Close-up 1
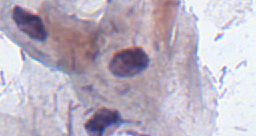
Papanicolaou-stained cervical smear at high power.
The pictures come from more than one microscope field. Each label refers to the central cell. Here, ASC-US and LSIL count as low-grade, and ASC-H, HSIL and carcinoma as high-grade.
{"grade": "NILM"}
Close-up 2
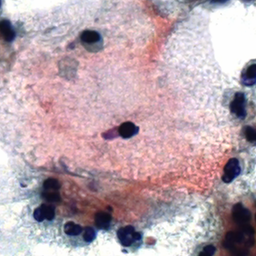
{"grade": "NILM"}
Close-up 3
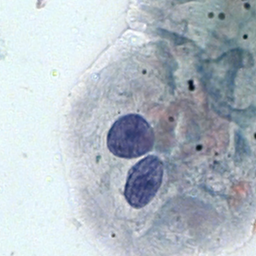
{"grade": "low-grade"}
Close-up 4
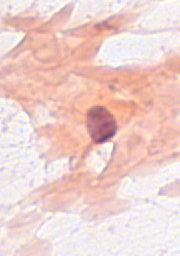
{"grade": "NILM"}
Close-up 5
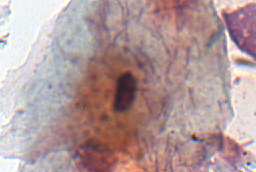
{"grade": "NILM"}
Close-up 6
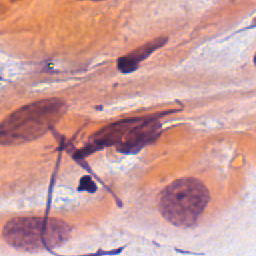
{"grade": "low-grade"}
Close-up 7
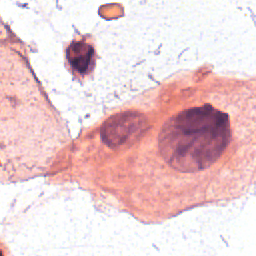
{"grade": "low-grade"}
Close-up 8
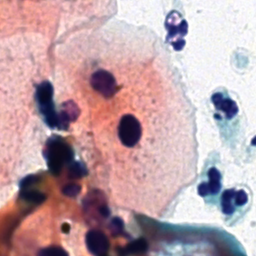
{"grade": "NILM"}